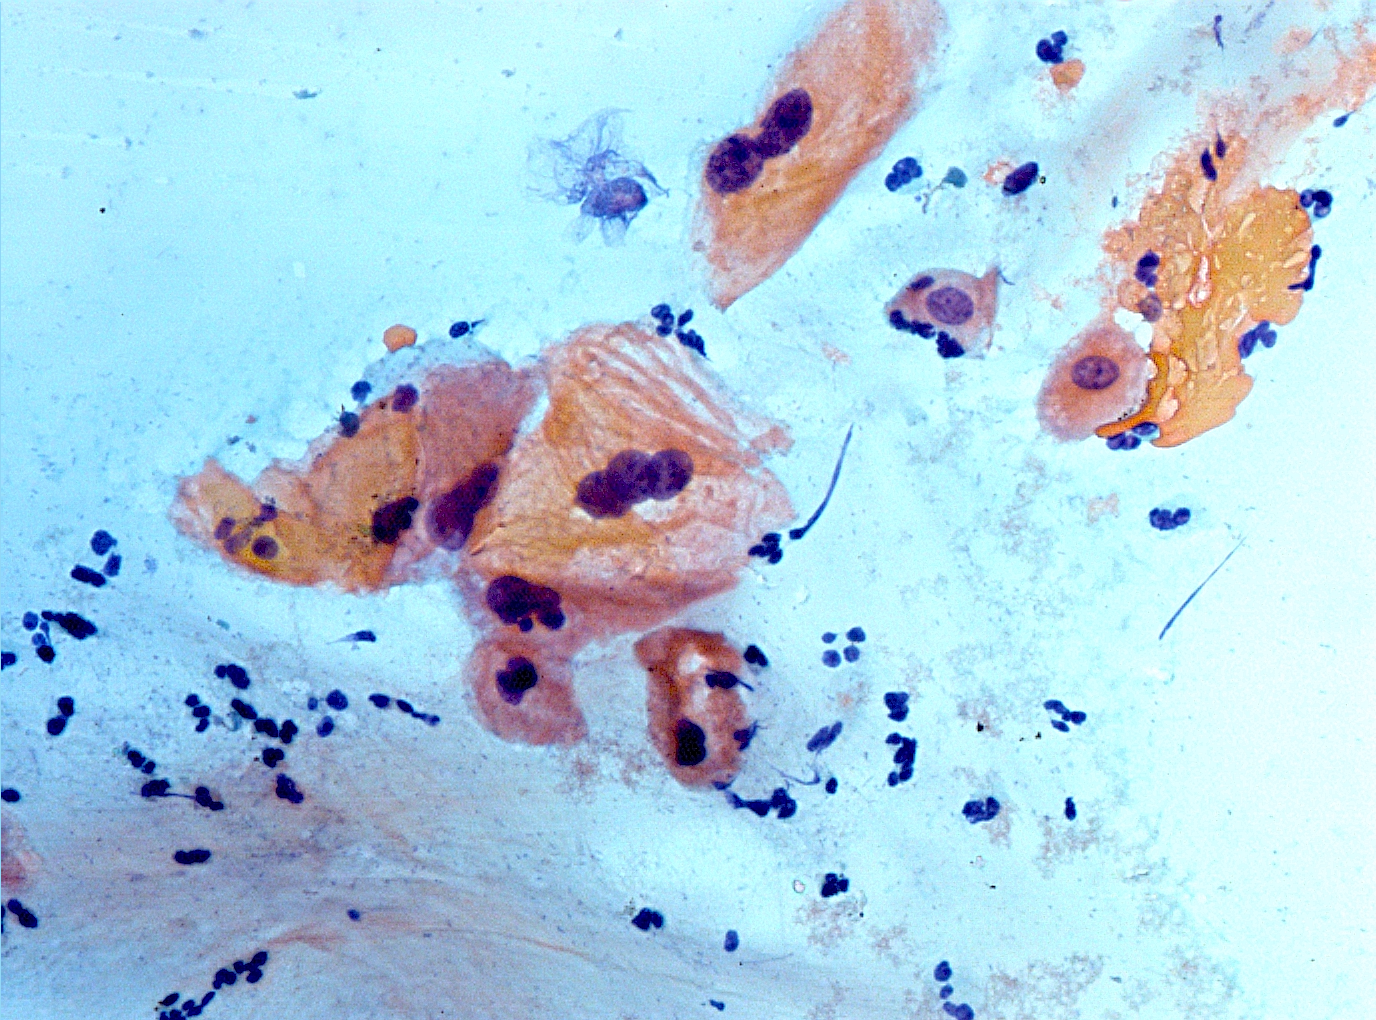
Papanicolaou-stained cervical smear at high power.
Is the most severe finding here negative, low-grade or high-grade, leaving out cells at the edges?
Low-grade (ASC-US or LSIL).
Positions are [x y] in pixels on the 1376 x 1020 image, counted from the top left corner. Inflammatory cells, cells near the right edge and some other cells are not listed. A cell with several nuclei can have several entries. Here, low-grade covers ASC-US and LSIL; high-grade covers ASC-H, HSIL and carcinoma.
- [786 121]: low-grade
- [733 160]: low-grade
- [947 302]: NILM
- [1095 371]: NILM
- [635 471]: low-grade
- [677 475]: low-grade
- [474 489]: low-grade
- [606 499]: low-grade
- [394 515]: low-grade
- [450 522]: low-grade
- [263 543]: NILM
- [515 597]: low-grade
- [552 614]: low-grade
- [529 665]: low-grade
- [511 683]: low-grade
- [691 726]: low-grade
- [691 752]: low-grade